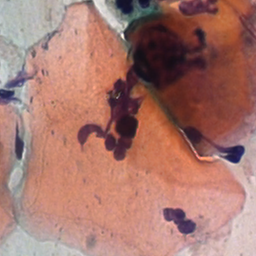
Conventional Pap smear, Papanicolaou stain, 40x objective.
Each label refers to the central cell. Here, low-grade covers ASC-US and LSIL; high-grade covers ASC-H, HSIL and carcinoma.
Read as negative for intraepithelial lesion or malignancy (NILM).